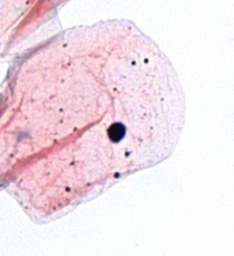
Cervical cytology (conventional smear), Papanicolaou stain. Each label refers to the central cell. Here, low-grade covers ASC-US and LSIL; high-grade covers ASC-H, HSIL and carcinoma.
Grade: negative for intraepithelial lesion or malignancy (NILM)